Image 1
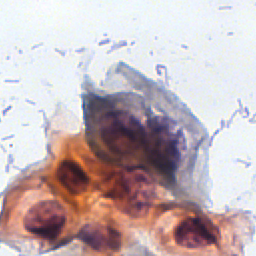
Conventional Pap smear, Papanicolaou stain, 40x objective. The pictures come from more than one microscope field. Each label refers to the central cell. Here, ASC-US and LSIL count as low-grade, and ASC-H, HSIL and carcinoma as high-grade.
Interpretation: atypical or low-grade squamous change (ASC-US or LSIL).
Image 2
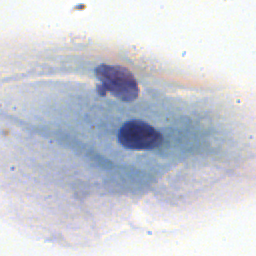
Seen here: negative for intraepithelial lesion or malignancy (NILM).
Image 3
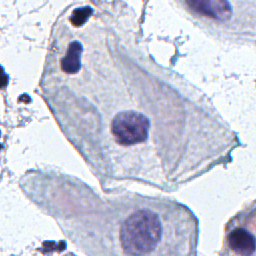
Read as negative for intraepithelial lesion or malignancy (NILM).
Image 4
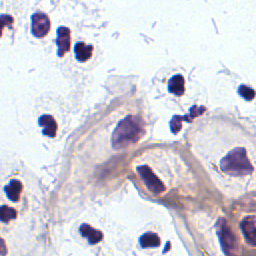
Read as atypical or low-grade squamous change (ASC-US or LSIL).
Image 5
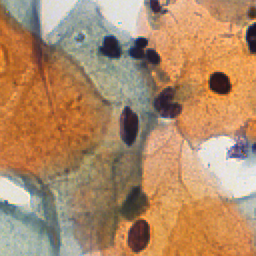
Negative for intraepithelial lesion or malignancy (NILM).
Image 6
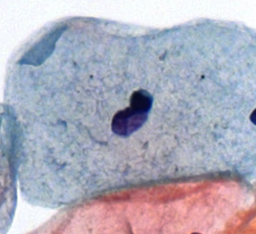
Read as negative for intraepithelial lesion or malignancy (NILM).